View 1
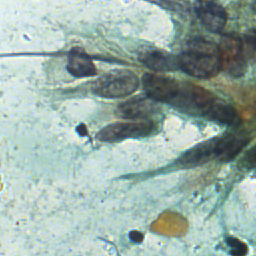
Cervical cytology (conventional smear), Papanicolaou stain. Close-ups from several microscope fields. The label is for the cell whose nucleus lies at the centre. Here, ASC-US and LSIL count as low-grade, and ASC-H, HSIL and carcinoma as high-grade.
Read as high-grade (ASC-H or worse).
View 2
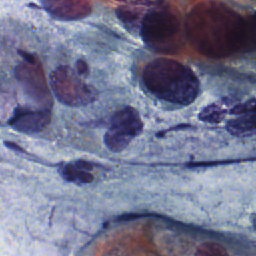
Read as high-grade (ASC-H or worse).